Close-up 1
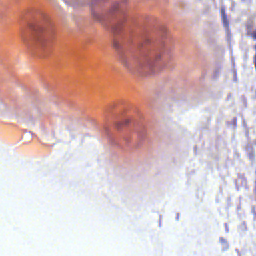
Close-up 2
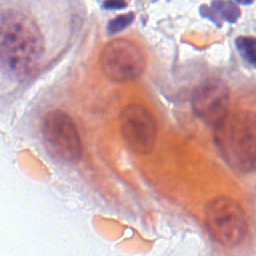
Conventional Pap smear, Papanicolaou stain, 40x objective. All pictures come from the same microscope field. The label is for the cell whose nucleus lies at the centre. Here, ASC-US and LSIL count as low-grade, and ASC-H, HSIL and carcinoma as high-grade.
{"close-up_1": "NILM", "close-up_2": "NILM"}